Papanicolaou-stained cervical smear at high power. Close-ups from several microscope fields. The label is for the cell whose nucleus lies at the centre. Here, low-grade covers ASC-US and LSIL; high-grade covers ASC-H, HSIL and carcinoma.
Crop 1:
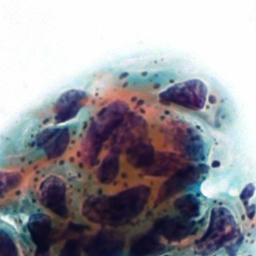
Interpretation: high-grade range, ASC-H to squamous cell carcinoma.
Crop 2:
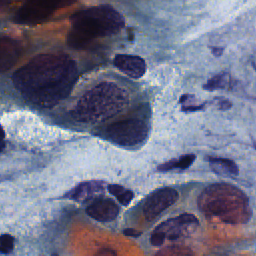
Seen here: high-grade range, ASC-H to squamous cell carcinoma.
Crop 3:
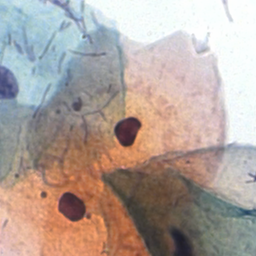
Read as NILM.
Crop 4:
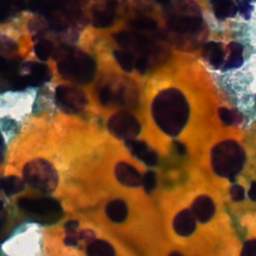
Interpretation: low-grade range, ASC-US to LSIL.
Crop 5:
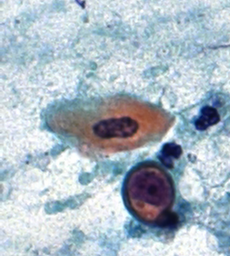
Classified as low-grade range, ASC-US to LSIL.